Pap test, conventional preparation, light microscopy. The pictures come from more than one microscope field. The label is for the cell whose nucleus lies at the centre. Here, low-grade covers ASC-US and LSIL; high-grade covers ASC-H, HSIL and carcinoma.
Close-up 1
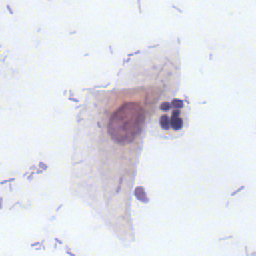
{"grade": "NILM"}
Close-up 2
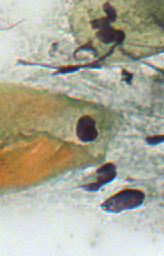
{"grade": "NILM"}
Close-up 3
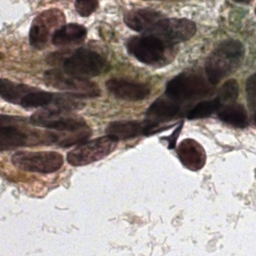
{"grade": "high-grade"}
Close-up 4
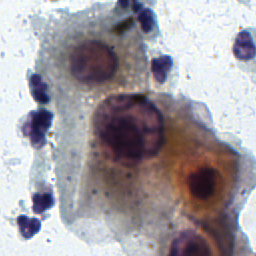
{"grade": "low-grade"}
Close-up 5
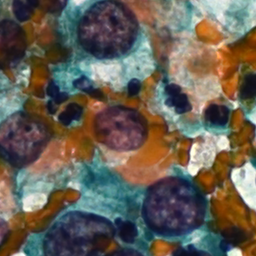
{"grade": "high-grade"}
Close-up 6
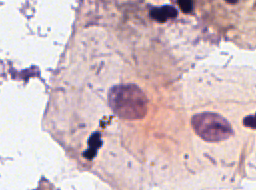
{"grade": "NILM"}
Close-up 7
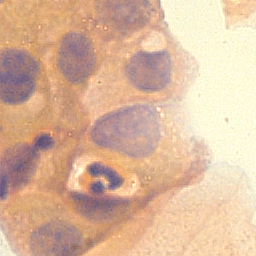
{"grade": "low-grade"}
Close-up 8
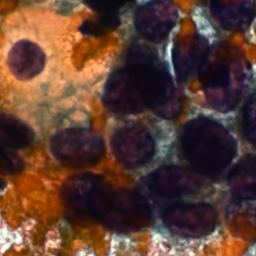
{"grade": "high-grade"}